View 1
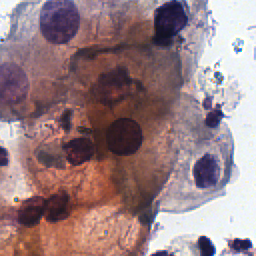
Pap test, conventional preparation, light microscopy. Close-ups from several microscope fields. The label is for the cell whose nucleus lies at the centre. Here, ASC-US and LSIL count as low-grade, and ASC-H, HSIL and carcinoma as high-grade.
Interpretation: low-grade (ASC-US or LSIL).
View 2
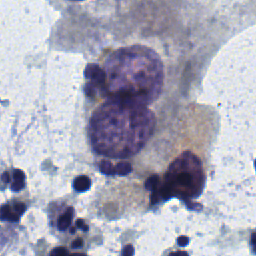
Seen here: low-grade (ASC-US or LSIL).